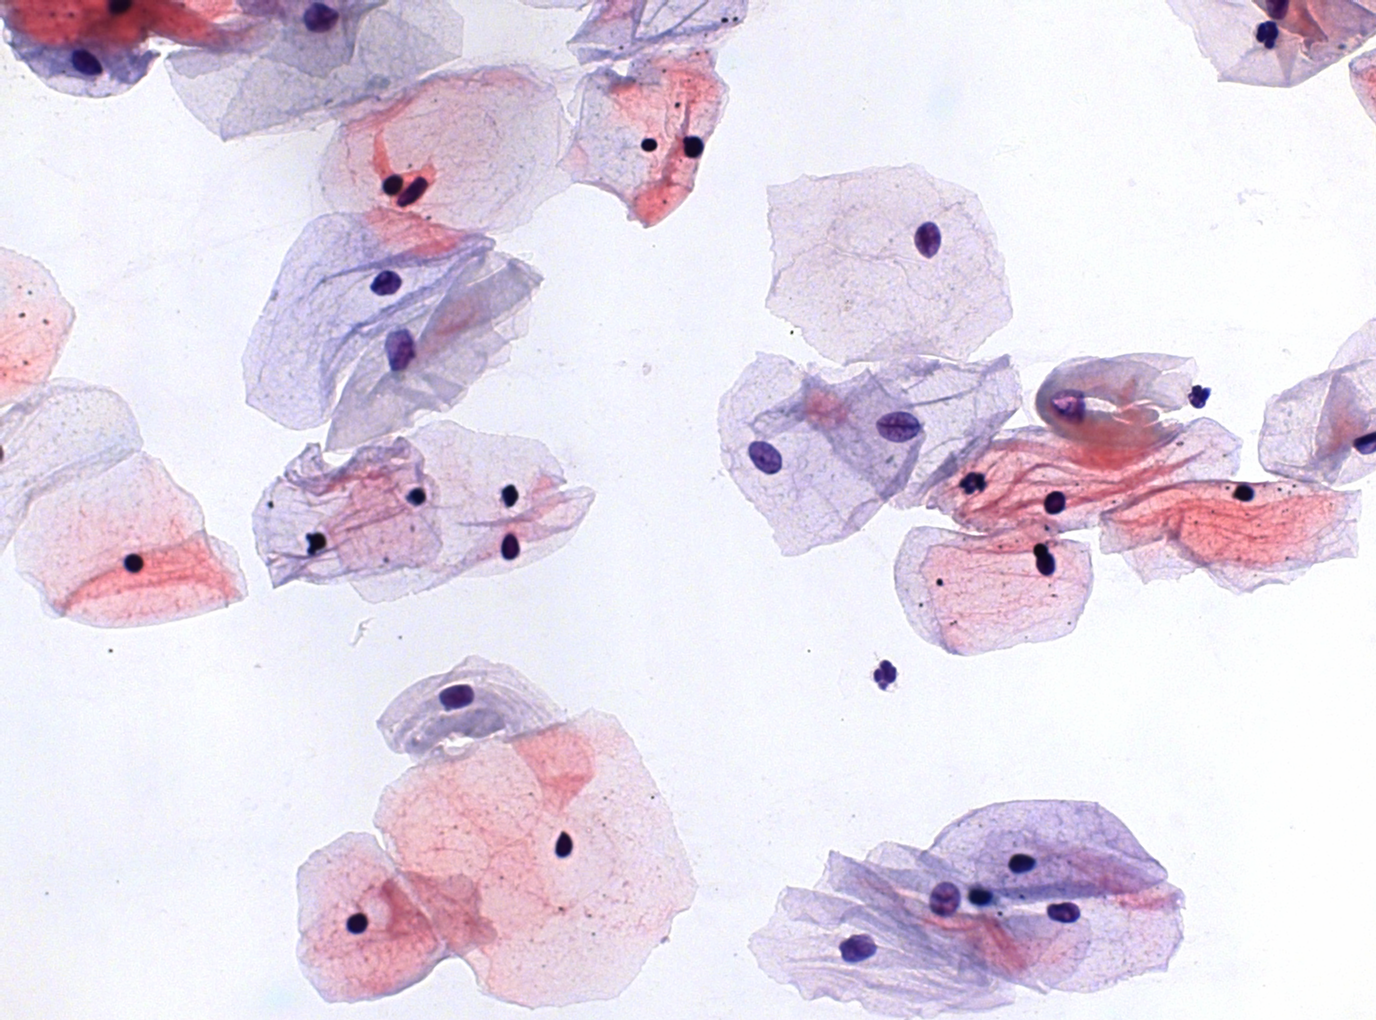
Pap test, conventional preparation, light microscopy.
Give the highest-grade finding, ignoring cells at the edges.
NILM.
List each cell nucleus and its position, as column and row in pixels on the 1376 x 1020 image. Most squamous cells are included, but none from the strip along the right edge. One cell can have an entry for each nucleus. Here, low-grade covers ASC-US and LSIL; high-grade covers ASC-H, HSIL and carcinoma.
NILM: column 321, row 13; column 87, row 64; column 651, row 143; column 697, row 145; column 395, row 183; column 413, row 194; column 929, row 234; column 389, row 282; column 402, row 349; column 1066, row 404; column 900, row 425; column 766, row 455; column 1243, row 491; column 510, row 496; column 419, row 497; column 1053, row 504; column 322, row 541; column 513, row 546; column 1041, row 550; column 133, row 559; column 1050, row 564; column 459, row 694; column 567, row 842; column 1022, row 859; column 981, row 893; column 946, row 898; column 1067, row 910; column 358, row 923; column 859, row 946